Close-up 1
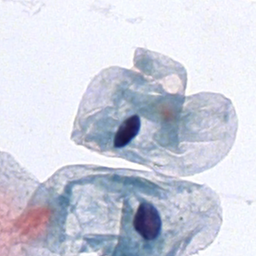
Papanicolaou-stained cervical smear at high power.
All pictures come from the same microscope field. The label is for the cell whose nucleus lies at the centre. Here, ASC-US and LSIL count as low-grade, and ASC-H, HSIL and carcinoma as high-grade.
{"grade": "NILM"}
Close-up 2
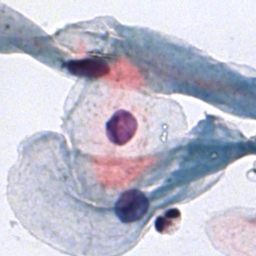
{"grade": "NILM"}
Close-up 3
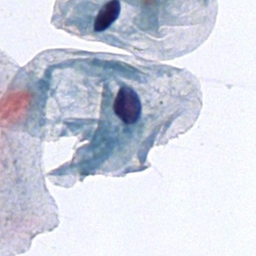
{"grade": "NILM"}
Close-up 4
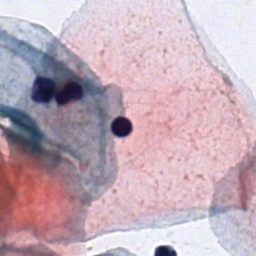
{"grade": "NILM"}